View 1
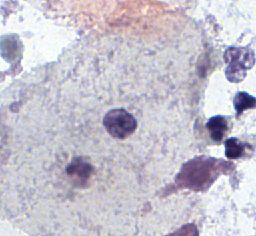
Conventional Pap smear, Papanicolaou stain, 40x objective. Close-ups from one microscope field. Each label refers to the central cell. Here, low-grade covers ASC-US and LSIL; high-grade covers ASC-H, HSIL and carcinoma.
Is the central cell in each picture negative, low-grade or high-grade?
Seen here: negative (NILM).
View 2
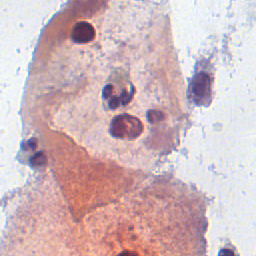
Interpretation: negative (NILM).
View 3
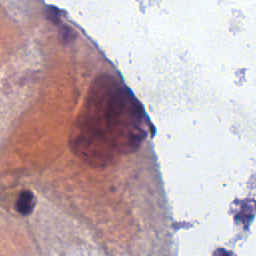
Seen here: low-grade.
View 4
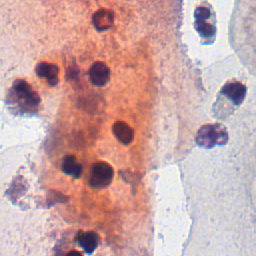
Negative (NILM).
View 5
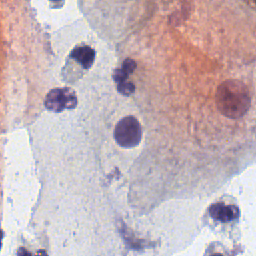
Read as negative (NILM).